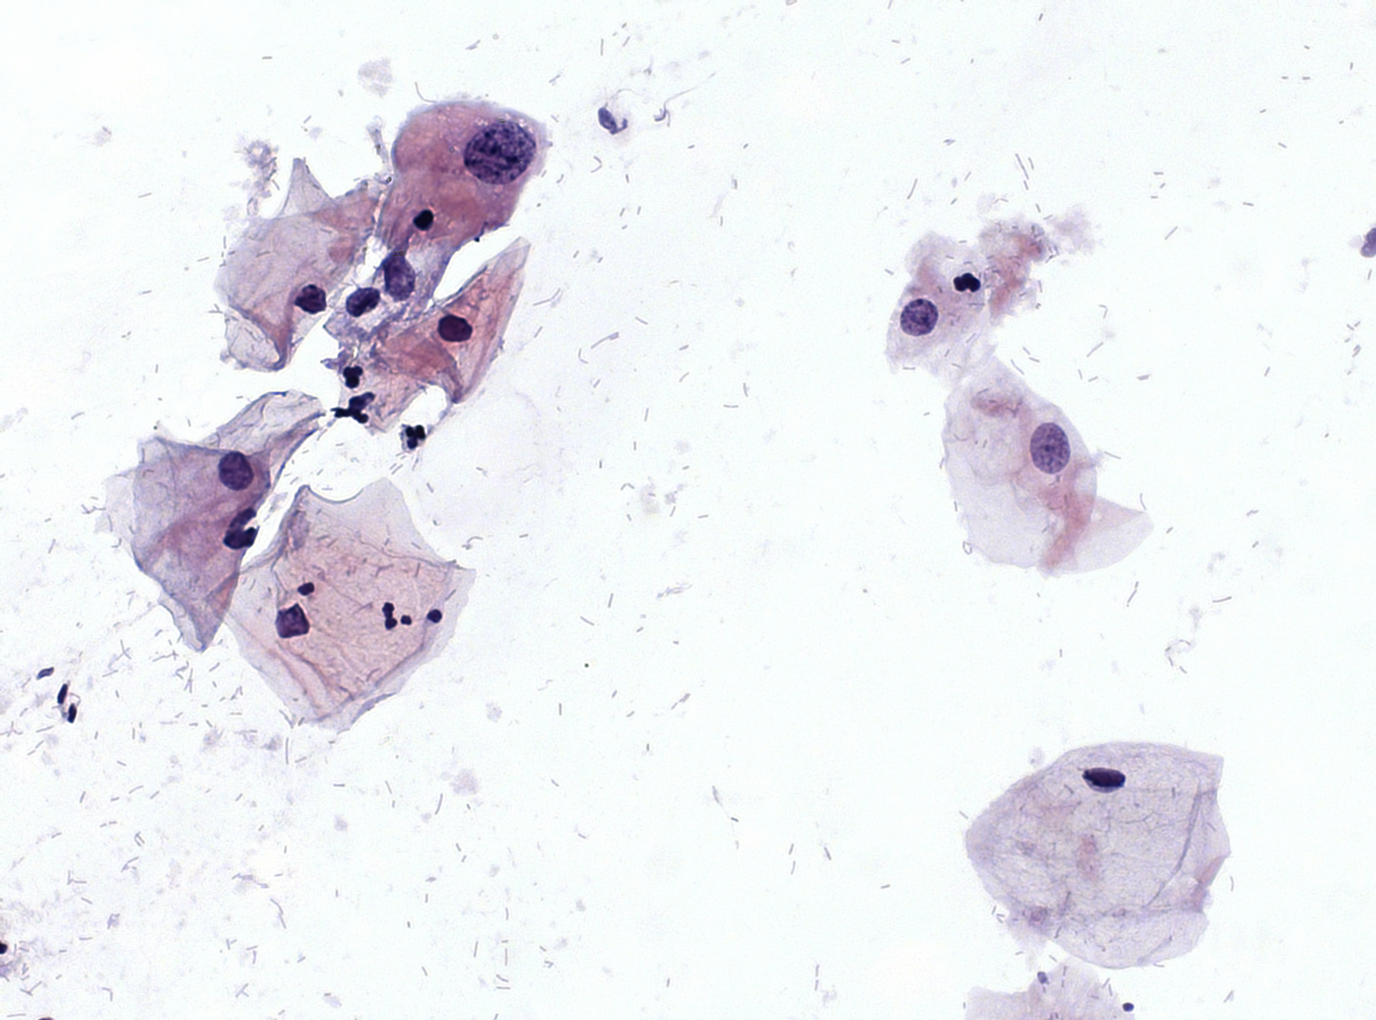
Cervical cytology (conventional smear), Papanicolaou stain.
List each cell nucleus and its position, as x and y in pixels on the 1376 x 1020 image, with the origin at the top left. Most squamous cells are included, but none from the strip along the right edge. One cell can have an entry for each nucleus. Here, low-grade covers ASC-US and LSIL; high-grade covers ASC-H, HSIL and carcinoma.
Low-grade at x=499, y=154
NILM at x=400, y=270
NILM at x=313, y=302
NILM at x=367, y=302
NILM at x=925, y=313
NILM at x=457, y=329
NILM at x=1049, y=447
NILM at x=234, y=468
NILM at x=298, y=619
NILM at x=1105, y=779
Listed nuclei by grade: 9 NILM and 1 low-grade.
Most severe finding listed: low-grade (ASC-US or LSIL).